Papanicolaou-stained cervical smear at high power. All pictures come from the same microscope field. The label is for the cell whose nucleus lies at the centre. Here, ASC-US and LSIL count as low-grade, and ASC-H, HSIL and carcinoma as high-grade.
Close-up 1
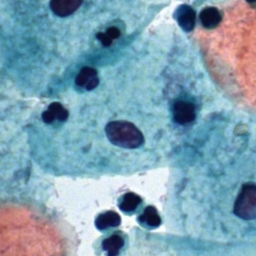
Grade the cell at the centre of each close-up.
Negative (NILM).
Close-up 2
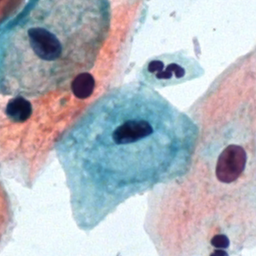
Interpretation: negative (NILM).
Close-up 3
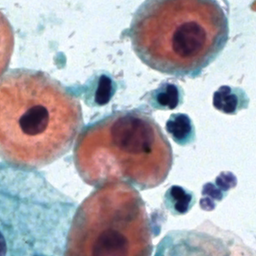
Read as negative (NILM).